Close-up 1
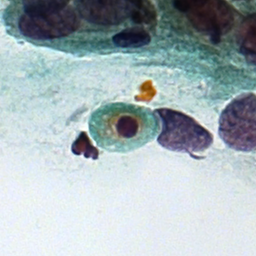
Pap test, conventional preparation, light microscopy.
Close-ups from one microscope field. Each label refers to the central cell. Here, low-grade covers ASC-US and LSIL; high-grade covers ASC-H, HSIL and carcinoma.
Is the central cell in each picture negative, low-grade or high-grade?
Classified as negative for intraepithelial lesion or malignancy (NILM).
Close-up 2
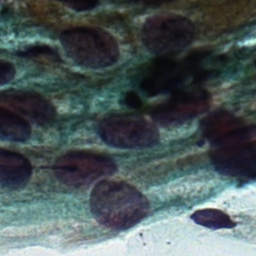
Seen here: high-grade (ASC-H or worse).
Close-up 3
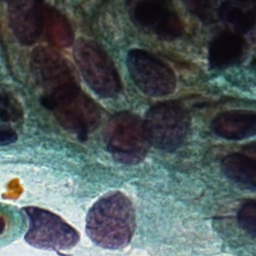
Classified as high-grade (ASC-H or worse).
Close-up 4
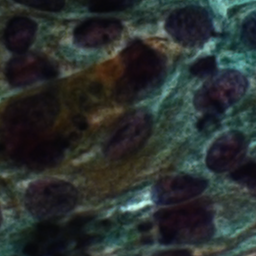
Read as high-grade (ASC-H or worse).